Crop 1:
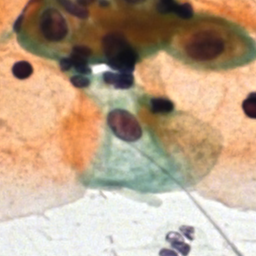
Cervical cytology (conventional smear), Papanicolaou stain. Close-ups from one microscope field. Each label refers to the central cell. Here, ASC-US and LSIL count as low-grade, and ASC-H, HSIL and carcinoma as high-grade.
Negative for intraepithelial lesion or malignancy (NILM).
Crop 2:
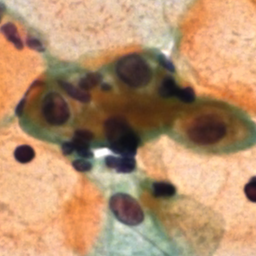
Interpretation: negative for intraepithelial lesion or malignancy (NILM).
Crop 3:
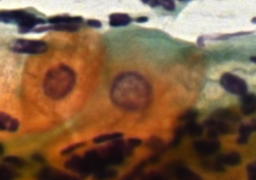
Interpretation: negative for intraepithelial lesion or malignancy (NILM).
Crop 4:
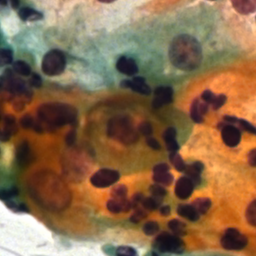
Seen here: negative for intraepithelial lesion or malignancy (NILM).
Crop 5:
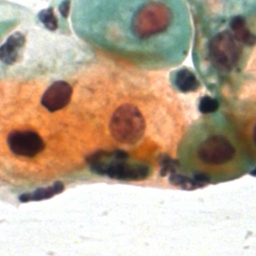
Classified as negative for intraepithelial lesion or malignancy (NILM).
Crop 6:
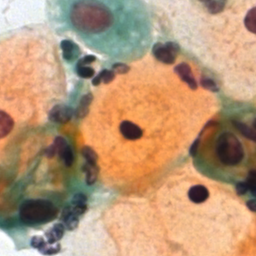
Seen here: negative for intraepithelial lesion or malignancy (NILM).